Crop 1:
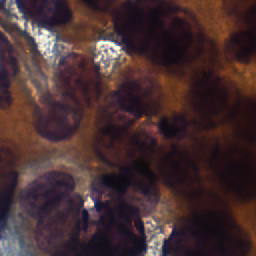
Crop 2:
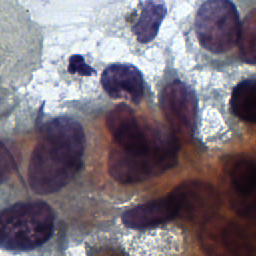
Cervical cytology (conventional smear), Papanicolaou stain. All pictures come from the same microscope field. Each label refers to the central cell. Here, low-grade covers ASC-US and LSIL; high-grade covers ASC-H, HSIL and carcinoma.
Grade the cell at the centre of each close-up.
Crop 1: high-grade (ASC-H or worse)
Crop 2: high-grade (ASC-H or worse)